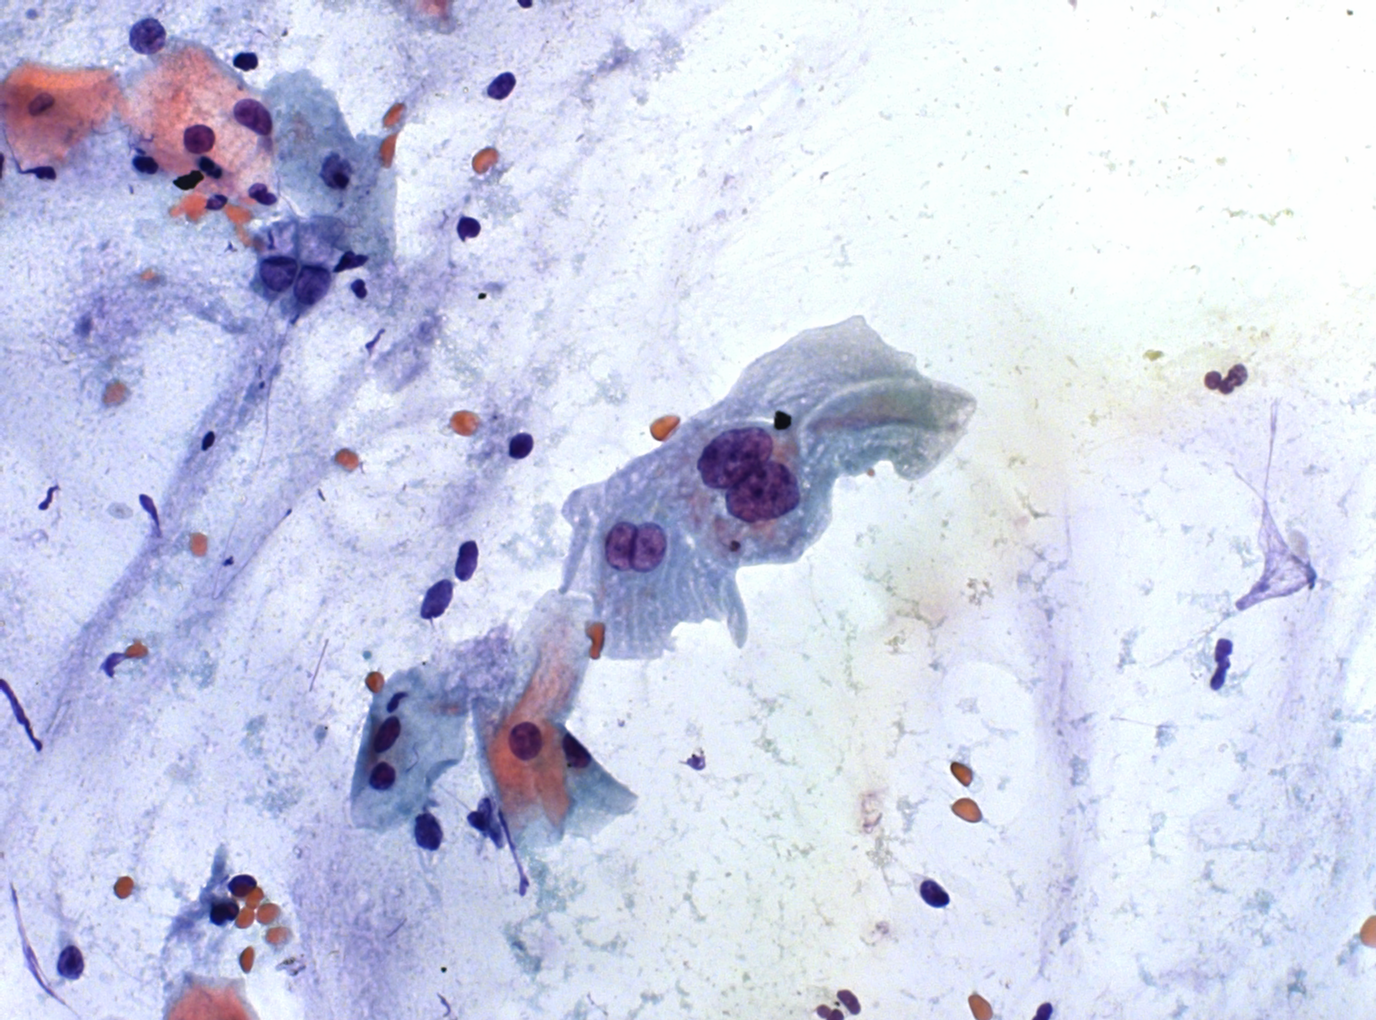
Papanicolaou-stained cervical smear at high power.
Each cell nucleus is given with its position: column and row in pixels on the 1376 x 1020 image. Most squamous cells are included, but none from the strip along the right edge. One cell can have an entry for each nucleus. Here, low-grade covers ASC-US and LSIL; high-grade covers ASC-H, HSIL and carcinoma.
Low-grade: column 732, row 457; column 765, row 492; column 622, row 548; column 650, row 548
Negative for intraepithelial lesion or malignancy (NILM): column 39, row 104; column 254, row 111; column 198, row 138; column 334, row 168; column 274, row 268; column 315, row 283; column 387, row 736; column 530, row 742; column 576, row 756; column 391, row 776
Listed nuclei by grade: 10 NILM and 4 low-grade.
Most severe finding listed: atypical or low-grade squamous change (ASC-US or LSIL).